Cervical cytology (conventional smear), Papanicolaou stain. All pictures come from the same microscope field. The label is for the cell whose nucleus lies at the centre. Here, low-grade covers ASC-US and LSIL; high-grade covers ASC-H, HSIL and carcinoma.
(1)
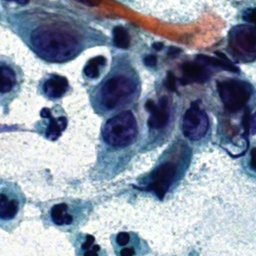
Interpretation: high-grade squamous abnormality (ASC-H, HSIL or carcinoma).
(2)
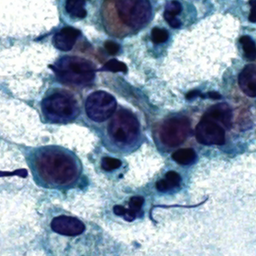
Read as high-grade squamous abnormality (ASC-H, HSIL or carcinoma).
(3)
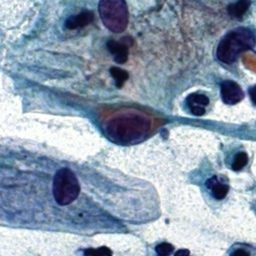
Interpretation: high-grade squamous abnormality (ASC-H, HSIL or carcinoma).
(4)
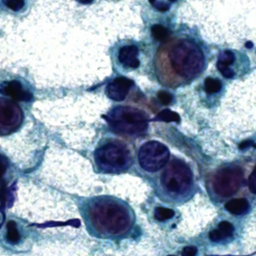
Read as high-grade squamous abnormality (ASC-H, HSIL or carcinoma).
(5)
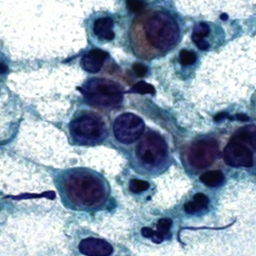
High-grade squamous abnormality (ASC-H, HSIL or carcinoma).